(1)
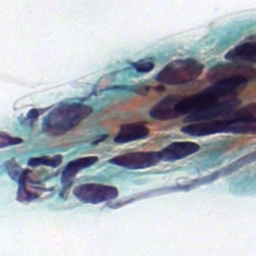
Pap test, conventional preparation, light microscopy.
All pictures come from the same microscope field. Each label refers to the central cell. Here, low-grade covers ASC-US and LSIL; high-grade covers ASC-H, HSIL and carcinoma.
Interpretation: high-grade (ASC-H or worse).
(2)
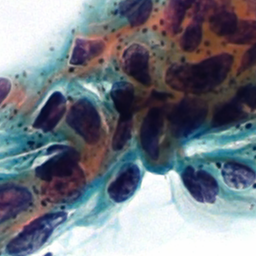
Classified as high-grade (ASC-H or worse).
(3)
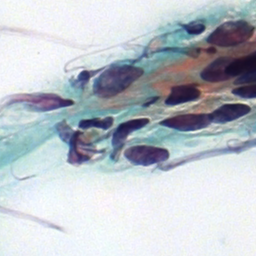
Read as high-grade (ASC-H or worse).
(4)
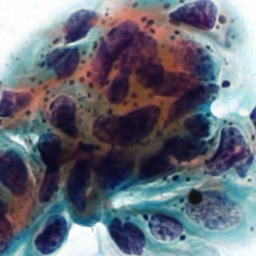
High-grade (ASC-H or worse).
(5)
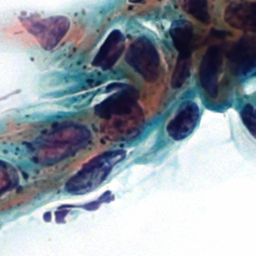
Seen here: high-grade (ASC-H or worse).
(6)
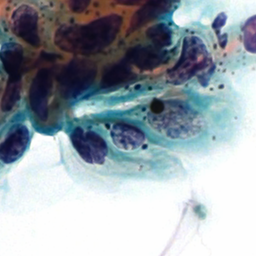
Read as high-grade (ASC-H or worse).
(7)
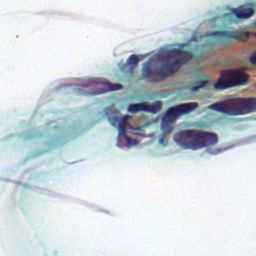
Read as high-grade (ASC-H or worse).
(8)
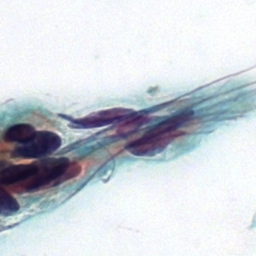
High-grade (ASC-H or worse).